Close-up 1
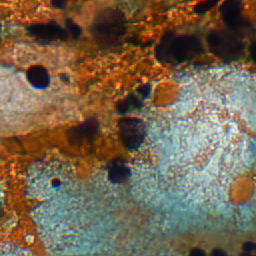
Pap test, conventional preparation, light microscopy.
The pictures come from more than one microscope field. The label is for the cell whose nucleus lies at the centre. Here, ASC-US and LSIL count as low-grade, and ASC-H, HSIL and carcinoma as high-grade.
Interpretation: negative (NILM).
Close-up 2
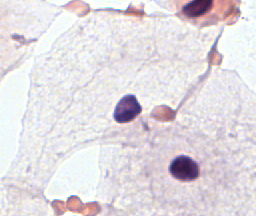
Read as negative (NILM).
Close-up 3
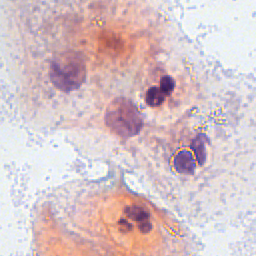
Read as negative (NILM).
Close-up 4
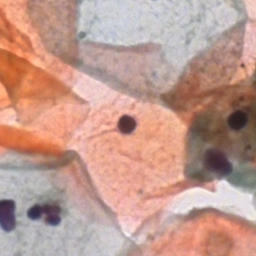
Read as negative (NILM).
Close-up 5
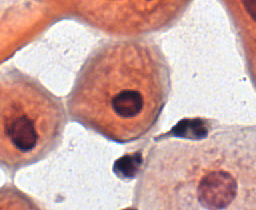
Negative (NILM).